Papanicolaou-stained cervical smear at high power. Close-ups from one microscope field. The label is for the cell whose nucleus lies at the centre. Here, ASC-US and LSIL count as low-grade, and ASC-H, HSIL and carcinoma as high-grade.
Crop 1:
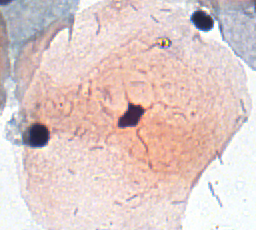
Seen here: negative for intraepithelial lesion or malignancy (NILM).
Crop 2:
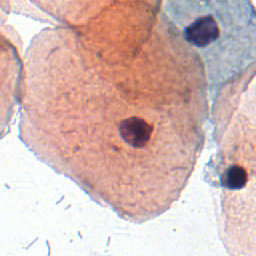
Classified as negative for intraepithelial lesion or malignancy (NILM).